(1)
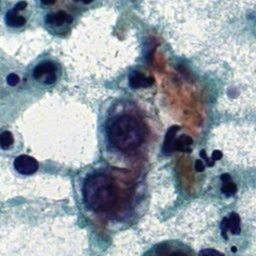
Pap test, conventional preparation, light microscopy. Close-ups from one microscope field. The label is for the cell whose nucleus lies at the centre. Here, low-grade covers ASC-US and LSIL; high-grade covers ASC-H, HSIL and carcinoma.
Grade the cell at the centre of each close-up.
High-grade squamous abnormality (ASC-H, HSIL or carcinoma).
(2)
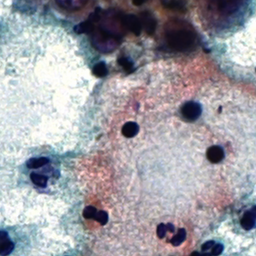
Read as NILM.
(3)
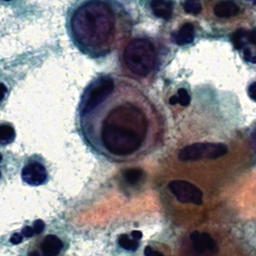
Seen here: high-grade squamous abnormality (ASC-H, HSIL or carcinoma).
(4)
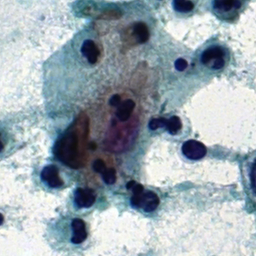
Seen here: low-grade.
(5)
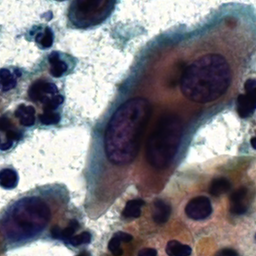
Classified as high-grade squamous abnormality (ASC-H, HSIL or carcinoma).
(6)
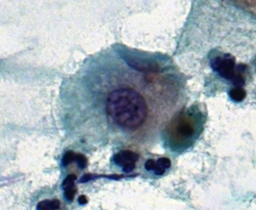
Low-grade.
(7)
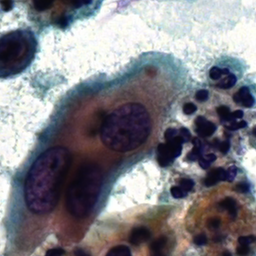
Read as high-grade squamous abnormality (ASC-H, HSIL or carcinoma).